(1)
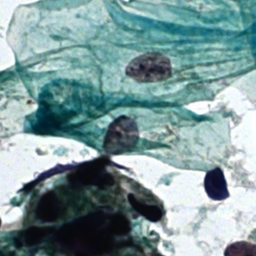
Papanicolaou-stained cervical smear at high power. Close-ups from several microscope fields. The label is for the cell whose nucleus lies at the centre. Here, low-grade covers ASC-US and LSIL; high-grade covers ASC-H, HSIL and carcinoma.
{"grade": "NILM"}
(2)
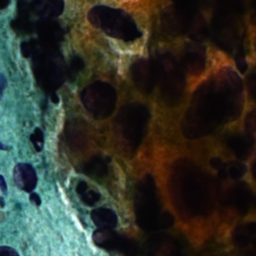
{"grade": "high-grade"}
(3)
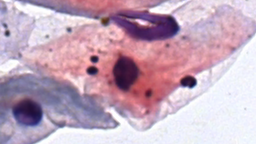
{"grade": "NILM"}